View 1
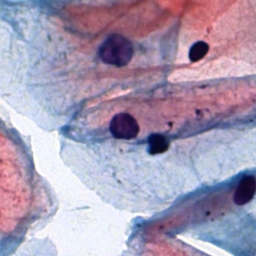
Cervical cytology (conventional smear), Papanicolaou stain.
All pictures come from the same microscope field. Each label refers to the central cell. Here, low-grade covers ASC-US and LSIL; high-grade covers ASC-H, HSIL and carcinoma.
Grade: negative for intraepithelial lesion or malignancy (NILM)
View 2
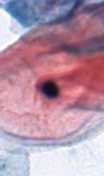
Grade: negative for intraepithelial lesion or malignancy (NILM)
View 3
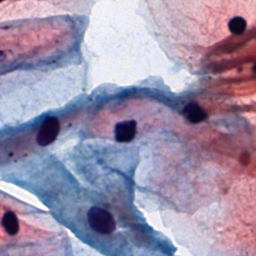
Grade: negative for intraepithelial lesion or malignancy (NILM)
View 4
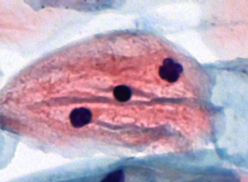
Grade: negative for intraepithelial lesion or malignancy (NILM)
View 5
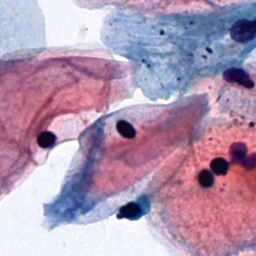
Grade: negative for intraepithelial lesion or malignancy (NILM)